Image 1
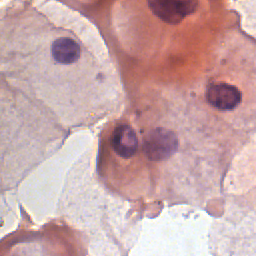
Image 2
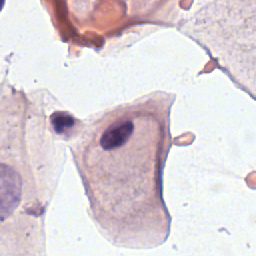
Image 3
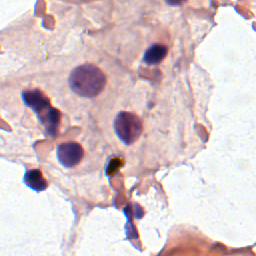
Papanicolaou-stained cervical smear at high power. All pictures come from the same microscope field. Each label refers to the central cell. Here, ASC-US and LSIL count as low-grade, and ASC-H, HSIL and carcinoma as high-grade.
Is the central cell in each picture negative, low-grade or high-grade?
Image 1: negative (NILM)
Image 2: negative (NILM)
Image 3: negative (NILM)